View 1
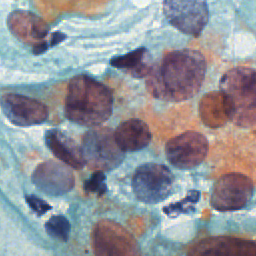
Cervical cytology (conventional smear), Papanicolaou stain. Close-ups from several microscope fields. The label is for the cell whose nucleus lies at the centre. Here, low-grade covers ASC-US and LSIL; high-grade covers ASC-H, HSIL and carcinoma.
{"grade": "high-grade"}
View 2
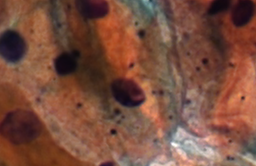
{"grade": "NILM"}
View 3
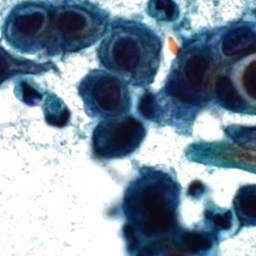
{"grade": "high-grade"}
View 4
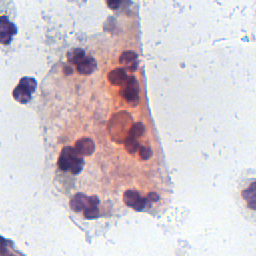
{"grade": "NILM"}
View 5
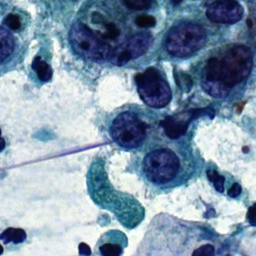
{"grade": "high-grade"}
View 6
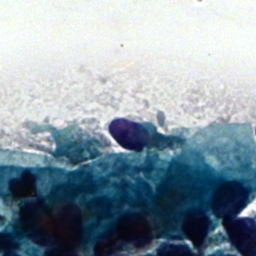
{"grade": "high-grade"}